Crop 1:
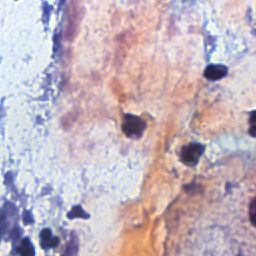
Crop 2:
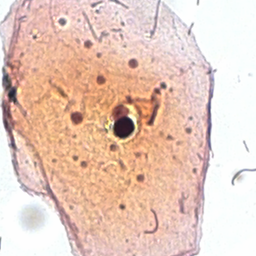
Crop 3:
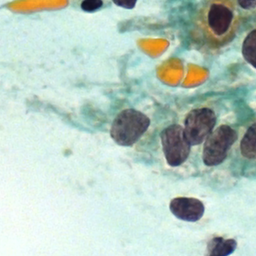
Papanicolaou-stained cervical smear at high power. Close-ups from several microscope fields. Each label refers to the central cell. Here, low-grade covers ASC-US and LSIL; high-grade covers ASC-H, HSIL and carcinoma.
{"crop_1": "NILM", "crop_2": "NILM", "crop_3": "NILM"}